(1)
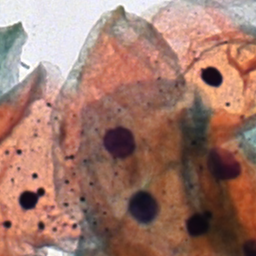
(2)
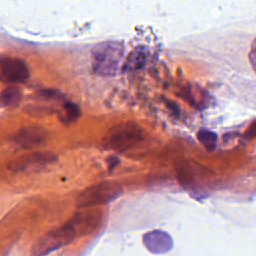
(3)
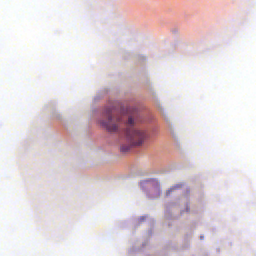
Pap test, conventional preparation, light microscopy.
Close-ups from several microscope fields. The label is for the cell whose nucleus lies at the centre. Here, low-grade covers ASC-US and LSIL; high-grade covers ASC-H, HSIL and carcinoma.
{"image_1": "NILM", "image_2": "low-grade", "image_3": "low-grade"}